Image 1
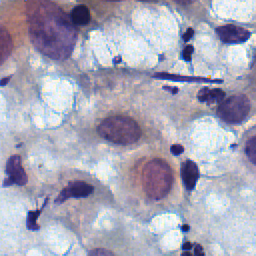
Conventional Pap smear, Papanicolaou stain, 40x objective.
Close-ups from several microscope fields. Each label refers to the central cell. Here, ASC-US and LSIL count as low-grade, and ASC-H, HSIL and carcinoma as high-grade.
Classified as NILM.
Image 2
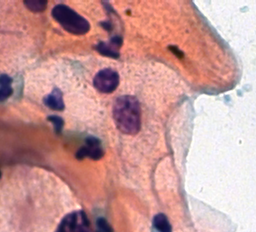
Classified as NILM.